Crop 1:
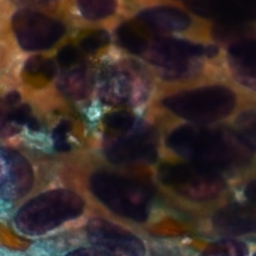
Pap test, conventional preparation, light microscopy.
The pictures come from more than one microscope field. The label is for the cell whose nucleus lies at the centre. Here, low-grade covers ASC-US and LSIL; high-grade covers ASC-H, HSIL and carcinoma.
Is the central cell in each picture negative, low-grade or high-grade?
Read as high-grade (ASC-H or worse).
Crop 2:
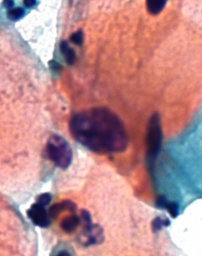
Low-grade (ASC-US or LSIL).
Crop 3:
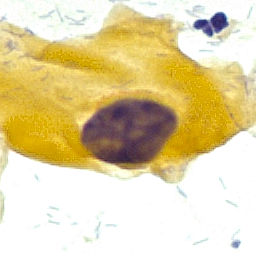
Classified as low-grade (ASC-US or LSIL).
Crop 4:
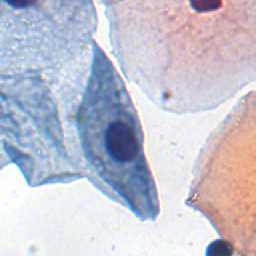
Read as negative (NILM).